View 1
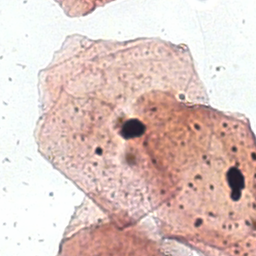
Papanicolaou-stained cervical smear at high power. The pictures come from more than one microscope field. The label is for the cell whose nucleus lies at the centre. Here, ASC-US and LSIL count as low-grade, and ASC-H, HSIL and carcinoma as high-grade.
Interpretation: negative for intraepithelial lesion or malignancy (NILM).
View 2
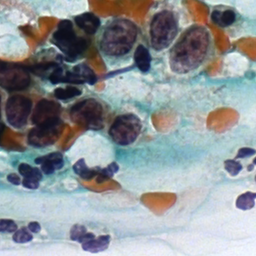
Classified as high-grade (ASC-H or worse).
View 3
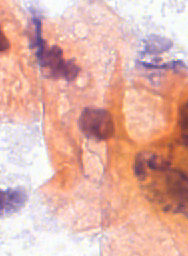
Seen here: negative for intraepithelial lesion or malignancy (NILM).
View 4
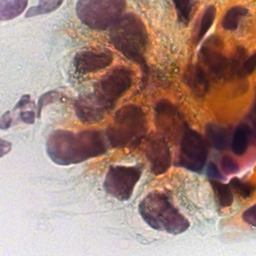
Interpretation: high-grade (ASC-H or worse).
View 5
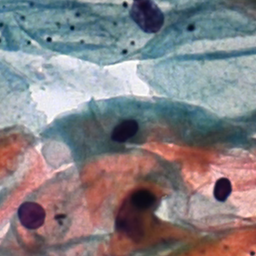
Negative for intraepithelial lesion or malignancy (NILM).
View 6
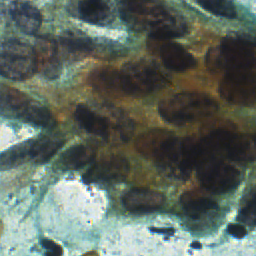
High-grade (ASC-H or worse).
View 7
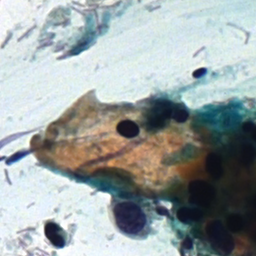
Classified as negative for intraepithelial lesion or malignancy (NILM).
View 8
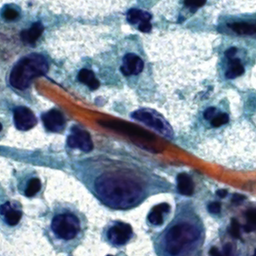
Interpretation: high-grade (ASC-H or worse).